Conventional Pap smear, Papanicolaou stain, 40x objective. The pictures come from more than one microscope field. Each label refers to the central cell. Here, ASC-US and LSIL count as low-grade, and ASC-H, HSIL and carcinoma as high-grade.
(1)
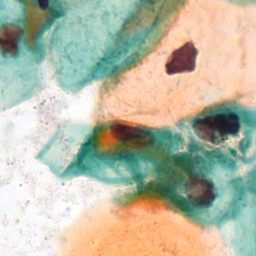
{"grade": "NILM"}
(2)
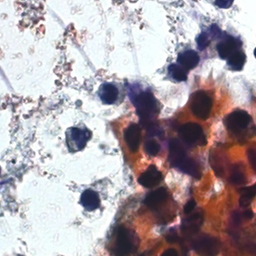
{"grade": "high-grade"}
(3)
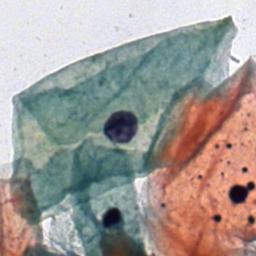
{"grade": "NILM"}
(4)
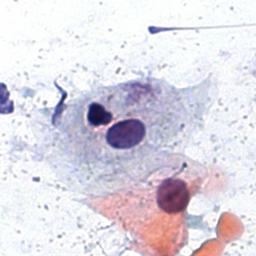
{"grade": "NILM"}
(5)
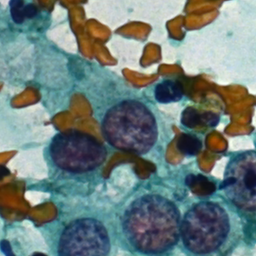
{"grade": "high-grade"}
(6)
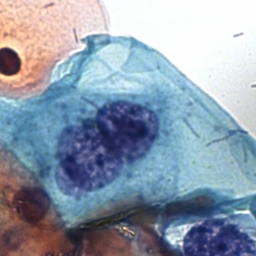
{"grade": "low-grade"}